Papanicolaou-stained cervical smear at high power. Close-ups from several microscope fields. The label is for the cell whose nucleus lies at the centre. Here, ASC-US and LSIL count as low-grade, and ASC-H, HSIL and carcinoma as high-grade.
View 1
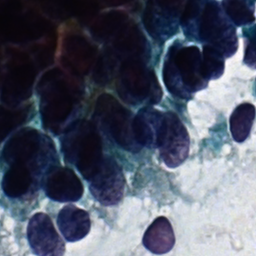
Grade: high-grade (ASC-H or worse)
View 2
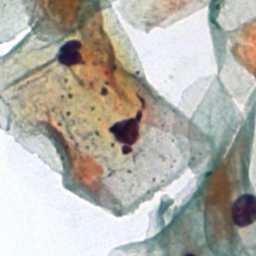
Grade: negative (NILM)
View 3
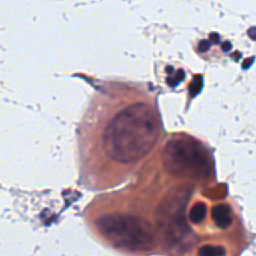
Grade: high-grade (ASC-H or worse)
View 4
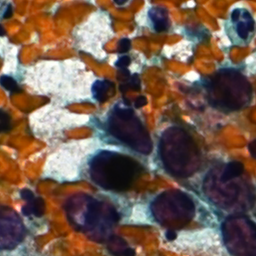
Grade: high-grade (ASC-H or worse)
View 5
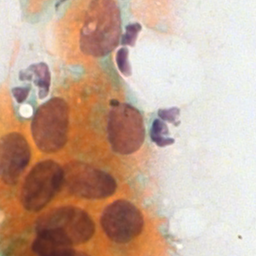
Grade: high-grade (ASC-H or worse)
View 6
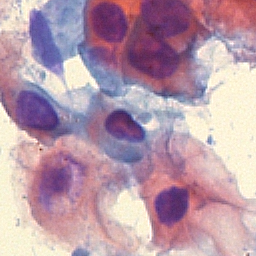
Grade: low-grade
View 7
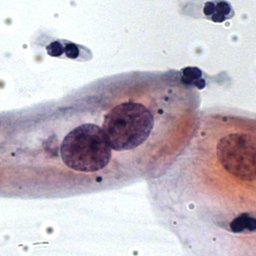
Grade: low-grade
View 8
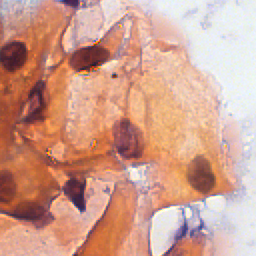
Grade: negative (NILM)